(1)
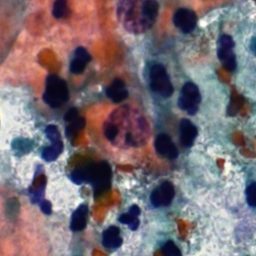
Papanicolaou-stained cervical smear at high power.
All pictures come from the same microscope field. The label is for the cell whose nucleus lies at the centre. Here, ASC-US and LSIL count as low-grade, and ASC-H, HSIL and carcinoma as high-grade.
High-grade squamous abnormality (ASC-H, HSIL or carcinoma).
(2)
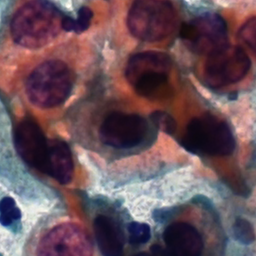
High-grade squamous abnormality (ASC-H, HSIL or carcinoma).
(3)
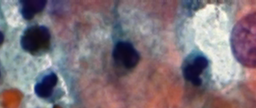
Seen here: NILM.
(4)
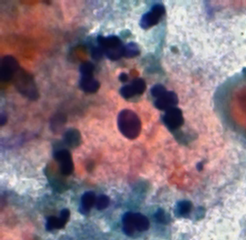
Interpretation: NILM.
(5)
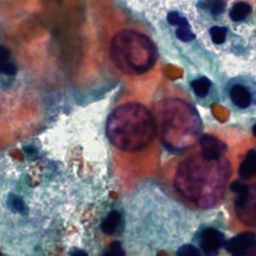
High-grade squamous abnormality (ASC-H, HSIL or carcinoma).
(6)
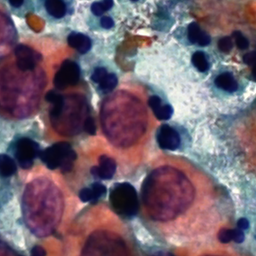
Read as high-grade squamous abnormality (ASC-H, HSIL or carcinoma).